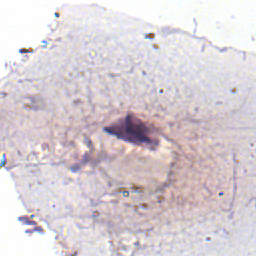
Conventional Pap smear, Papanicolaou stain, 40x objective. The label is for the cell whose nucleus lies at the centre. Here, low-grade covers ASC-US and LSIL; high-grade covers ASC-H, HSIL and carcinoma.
Interpretation: NILM.